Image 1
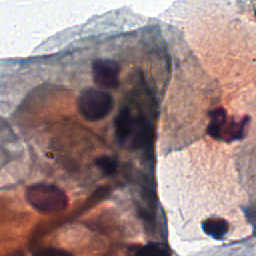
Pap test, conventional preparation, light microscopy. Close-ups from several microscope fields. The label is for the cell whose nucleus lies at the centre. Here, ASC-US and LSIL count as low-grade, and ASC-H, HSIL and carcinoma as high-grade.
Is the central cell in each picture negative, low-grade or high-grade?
Read as atypical or low-grade squamous change (ASC-US or LSIL).
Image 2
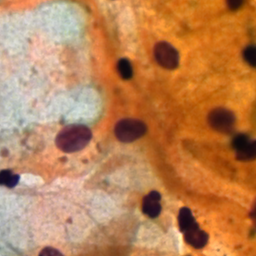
Seen here: negative (NILM).
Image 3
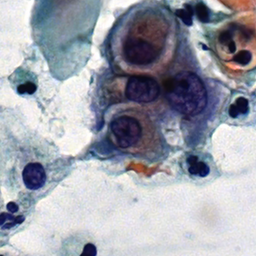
High-grade.
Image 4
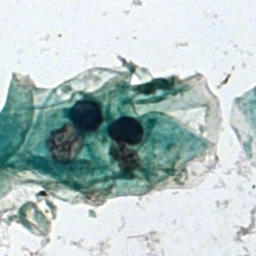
Seen here: negative (NILM).
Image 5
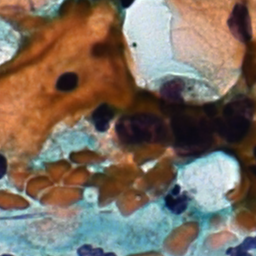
High-grade.